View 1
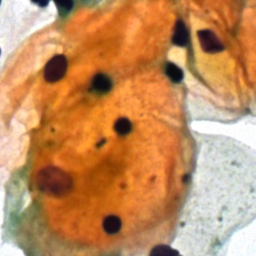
Conventional Pap smear, Papanicolaou stain, 40x objective.
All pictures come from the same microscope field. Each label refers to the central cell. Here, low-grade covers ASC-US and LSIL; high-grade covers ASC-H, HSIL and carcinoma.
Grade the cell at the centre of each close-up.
Read as NILM.
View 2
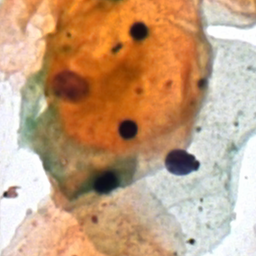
NILM.
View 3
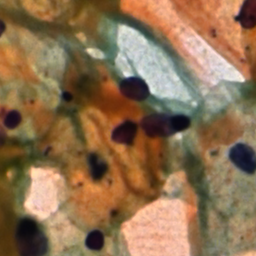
NILM.
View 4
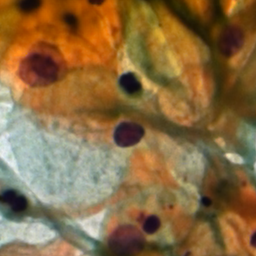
Read as NILM.